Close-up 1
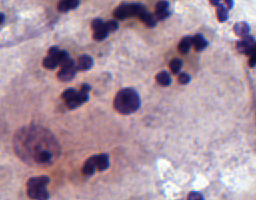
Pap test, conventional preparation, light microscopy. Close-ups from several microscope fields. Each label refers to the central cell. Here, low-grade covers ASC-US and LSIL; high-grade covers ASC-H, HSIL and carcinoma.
Grade: negative for intraepithelial lesion or malignancy (NILM)
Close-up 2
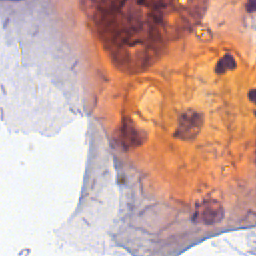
Grade: negative for intraepithelial lesion or malignancy (NILM)
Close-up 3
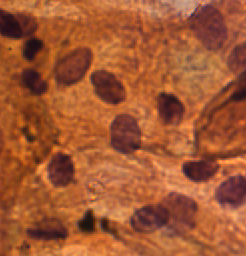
Grade: negative for intraepithelial lesion or malignancy (NILM)
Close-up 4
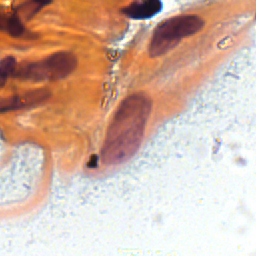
Grade: low-grade range, ASC-US to LSIL
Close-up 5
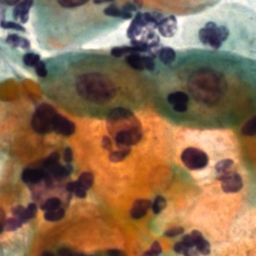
Grade: negative for intraepithelial lesion or malignancy (NILM)
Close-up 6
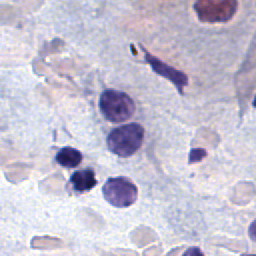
Grade: negative for intraepithelial lesion or malignancy (NILM)